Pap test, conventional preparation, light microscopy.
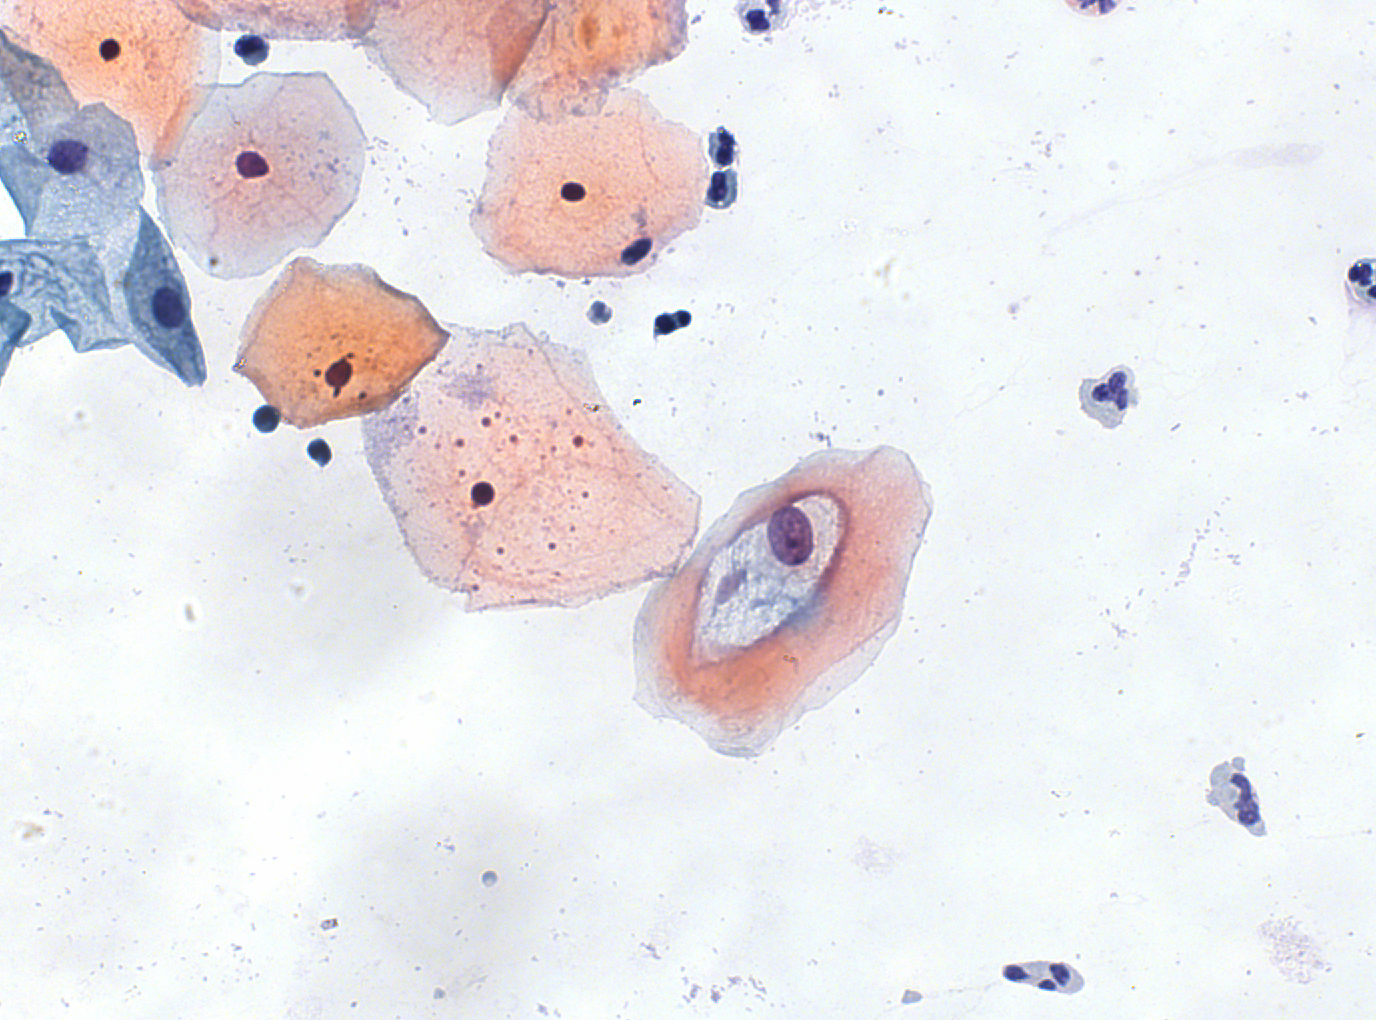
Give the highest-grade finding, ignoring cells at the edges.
Low-grade (ASC-US or LSIL).
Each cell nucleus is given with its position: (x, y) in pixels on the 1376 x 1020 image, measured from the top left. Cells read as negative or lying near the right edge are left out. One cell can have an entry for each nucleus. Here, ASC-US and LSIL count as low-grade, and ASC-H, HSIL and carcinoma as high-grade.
1. Low-grade (ASC-US or LSIL): (798, 541)